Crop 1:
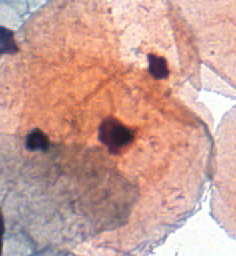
Conventional Pap smear, Papanicolaou stain, 40x objective.
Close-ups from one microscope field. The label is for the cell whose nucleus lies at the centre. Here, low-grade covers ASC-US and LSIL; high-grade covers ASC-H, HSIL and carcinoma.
Grade: NILM
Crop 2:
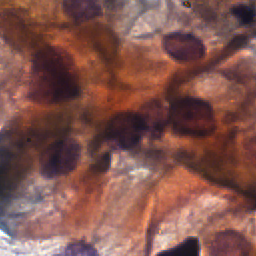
Grade: low-grade range, ASC-US to LSIL
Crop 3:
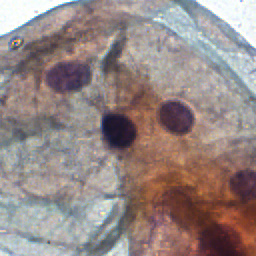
Grade: NILM
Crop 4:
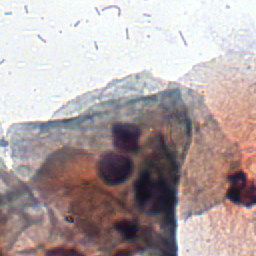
Grade: low-grade range, ASC-US to LSIL